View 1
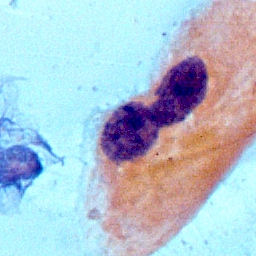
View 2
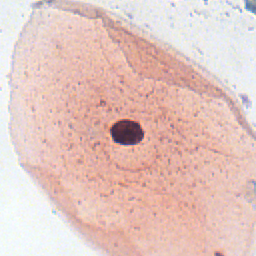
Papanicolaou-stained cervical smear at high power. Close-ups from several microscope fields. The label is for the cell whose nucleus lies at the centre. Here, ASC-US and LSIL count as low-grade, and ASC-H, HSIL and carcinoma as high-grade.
View 1: atypical or low-grade squamous change (ASC-US or LSIL)
View 2: NILM